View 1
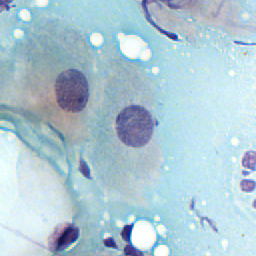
Pap test, conventional preparation, light microscopy.
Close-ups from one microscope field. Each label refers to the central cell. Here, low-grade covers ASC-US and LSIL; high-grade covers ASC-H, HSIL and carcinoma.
Interpretation: negative for intraepithelial lesion or malignancy (NILM).
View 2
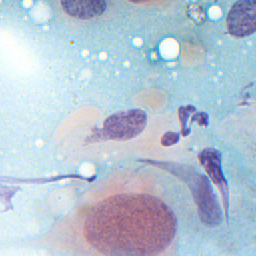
Negative for intraepithelial lesion or malignancy (NILM).
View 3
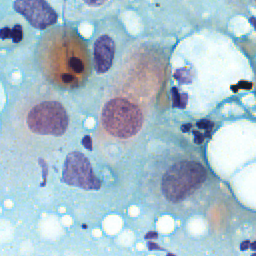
Seen here: negative for intraepithelial lesion or malignancy (NILM).